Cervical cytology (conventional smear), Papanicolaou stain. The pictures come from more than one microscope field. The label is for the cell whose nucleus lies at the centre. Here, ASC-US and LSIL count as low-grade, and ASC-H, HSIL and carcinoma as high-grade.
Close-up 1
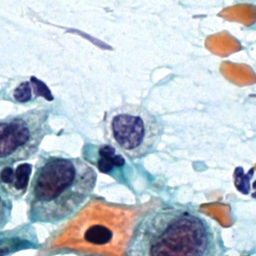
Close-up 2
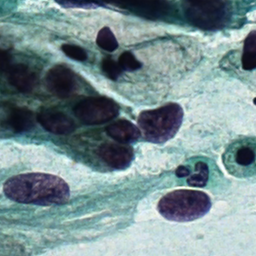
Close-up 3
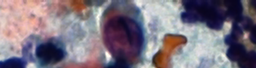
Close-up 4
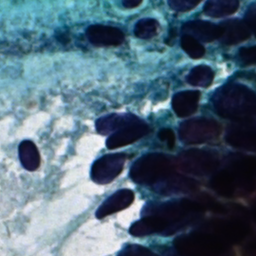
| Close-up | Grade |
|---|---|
| 1 | high-grade squamous abnormality (ASC-H, HSIL or carcinoma) |
| 2 | high-grade squamous abnormality (ASC-H, HSIL or carcinoma) |
| 3 | high-grade squamous abnormality (ASC-H, HSIL or carcinoma) |
| 4 | high-grade squamous abnormality (ASC-H, HSIL or carcinoma) |